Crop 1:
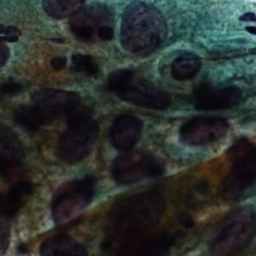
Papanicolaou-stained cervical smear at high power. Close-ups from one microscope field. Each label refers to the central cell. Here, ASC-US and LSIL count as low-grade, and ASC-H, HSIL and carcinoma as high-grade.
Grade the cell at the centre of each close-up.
Seen here: high-grade squamous abnormality (ASC-H, HSIL or carcinoma).
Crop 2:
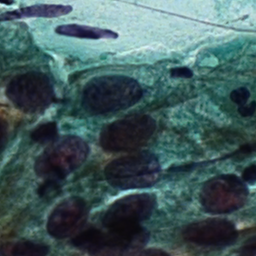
Interpretation: high-grade squamous abnormality (ASC-H, HSIL or carcinoma).